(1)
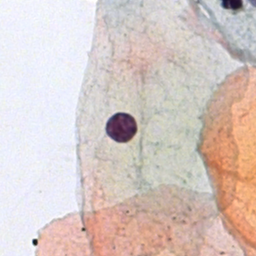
Conventional Pap smear, Papanicolaou stain, 40x objective.
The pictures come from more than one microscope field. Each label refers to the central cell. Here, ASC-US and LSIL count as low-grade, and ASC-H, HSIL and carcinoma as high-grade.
Negative for intraepithelial lesion or malignancy (NILM).
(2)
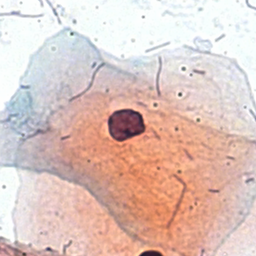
Read as negative for intraepithelial lesion or malignancy (NILM).
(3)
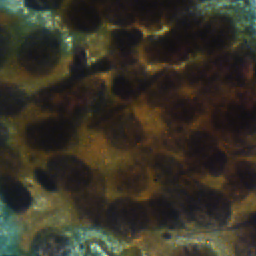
Interpretation: high-grade range, ASC-H to squamous cell carcinoma.